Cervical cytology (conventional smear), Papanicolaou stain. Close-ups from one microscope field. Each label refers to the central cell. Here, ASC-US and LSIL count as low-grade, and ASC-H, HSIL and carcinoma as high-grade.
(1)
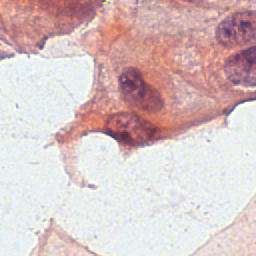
Interpretation: low-grade.
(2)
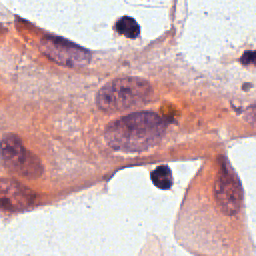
Low-grade.
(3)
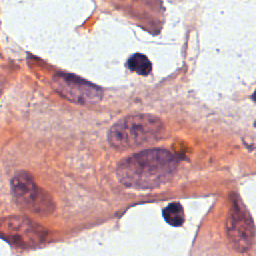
Read as low-grade.
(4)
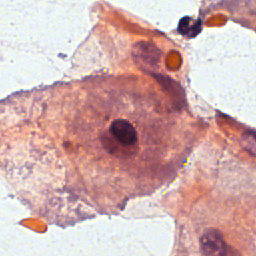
Interpretation: negative for intraepithelial lesion or malignancy (NILM).